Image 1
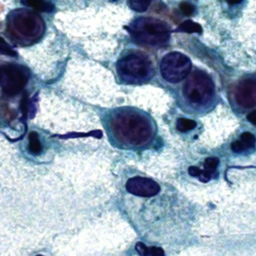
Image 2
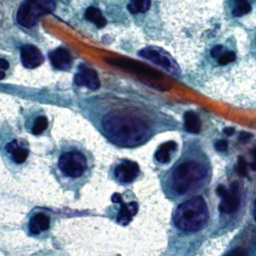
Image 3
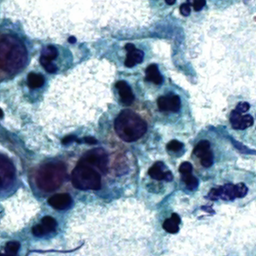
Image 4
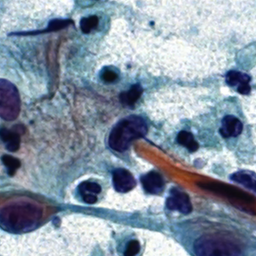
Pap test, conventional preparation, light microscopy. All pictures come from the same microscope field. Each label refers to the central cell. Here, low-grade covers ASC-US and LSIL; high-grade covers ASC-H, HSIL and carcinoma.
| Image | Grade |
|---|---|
| 1 | high-grade squamous abnormality (ASC-H, HSIL or carcinoma) |
| 2 | high-grade squamous abnormality (ASC-H, HSIL or carcinoma) |
| 3 | high-grade squamous abnormality (ASC-H, HSIL or carcinoma) |
| 4 | high-grade squamous abnormality (ASC-H, HSIL or carcinoma) |